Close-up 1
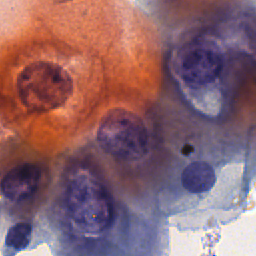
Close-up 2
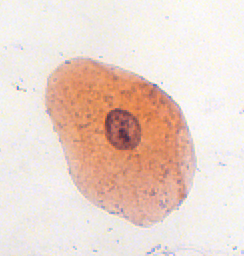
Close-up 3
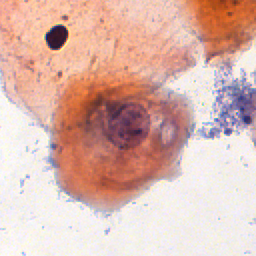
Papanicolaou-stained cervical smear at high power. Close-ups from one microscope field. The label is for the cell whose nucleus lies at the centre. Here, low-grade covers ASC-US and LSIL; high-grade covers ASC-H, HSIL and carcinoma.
{"close-up_1": "low-grade", "close-up_2": "NILM", "close-up_3": "low-grade"}